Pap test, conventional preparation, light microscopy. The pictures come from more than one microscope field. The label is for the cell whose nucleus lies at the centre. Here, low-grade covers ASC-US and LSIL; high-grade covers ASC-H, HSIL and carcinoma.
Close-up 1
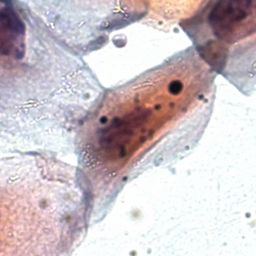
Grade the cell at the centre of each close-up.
Seen here: low-grade range, ASC-US to LSIL.
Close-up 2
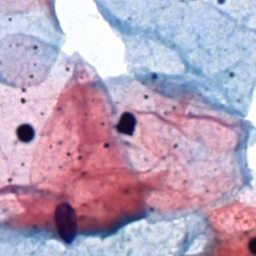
Seen here: negative for intraepithelial lesion or malignancy (NILM).
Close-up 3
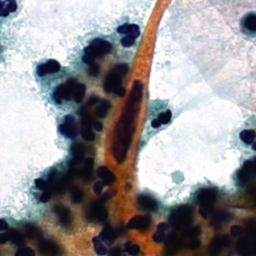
High-grade.
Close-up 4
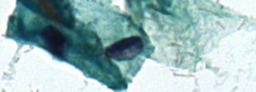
Seen here: negative for intraepithelial lesion or malignancy (NILM).
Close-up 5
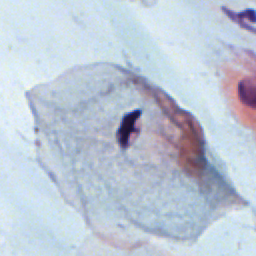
Classified as negative for intraepithelial lesion or malignancy (NILM).
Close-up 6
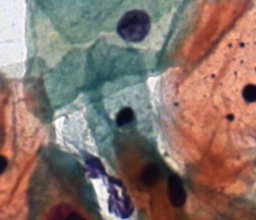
Negative for intraepithelial lesion or malignancy (NILM).